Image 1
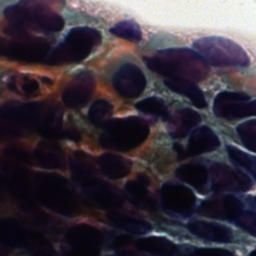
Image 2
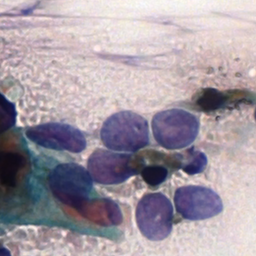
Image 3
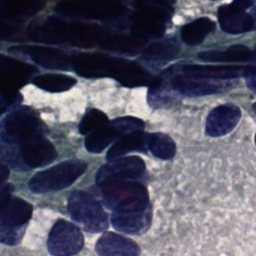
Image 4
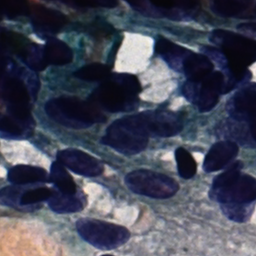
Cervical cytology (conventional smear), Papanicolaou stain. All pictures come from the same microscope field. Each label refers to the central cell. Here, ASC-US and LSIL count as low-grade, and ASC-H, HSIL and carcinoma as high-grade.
Image 1: high-grade range, ASC-H to squamous cell carcinoma
Image 2: high-grade range, ASC-H to squamous cell carcinoma
Image 3: high-grade range, ASC-H to squamous cell carcinoma
Image 4: high-grade range, ASC-H to squamous cell carcinoma